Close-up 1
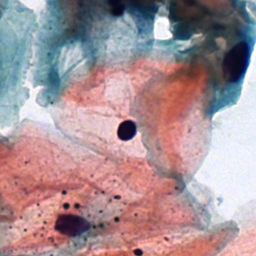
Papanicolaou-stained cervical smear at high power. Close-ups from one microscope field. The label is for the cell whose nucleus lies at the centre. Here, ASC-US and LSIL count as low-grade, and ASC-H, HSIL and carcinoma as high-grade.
Interpretation: negative for intraepithelial lesion or malignancy (NILM).
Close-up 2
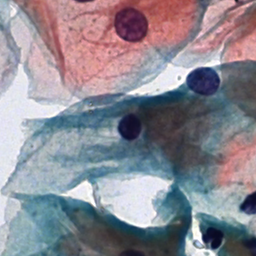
Negative for intraepithelial lesion or malignancy (NILM).
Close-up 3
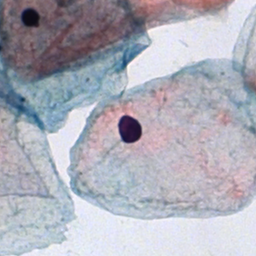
Interpretation: negative for intraepithelial lesion or malignancy (NILM).
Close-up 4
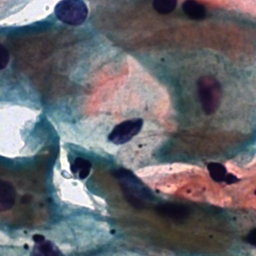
Read as negative for intraepithelial lesion or malignancy (NILM).
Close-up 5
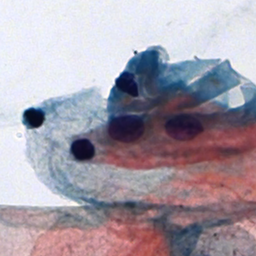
Classified as negative for intraepithelial lesion or malignancy (NILM).